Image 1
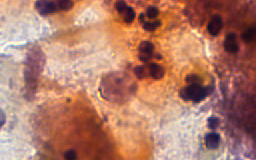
Papanicolaou-stained cervical smear at high power.
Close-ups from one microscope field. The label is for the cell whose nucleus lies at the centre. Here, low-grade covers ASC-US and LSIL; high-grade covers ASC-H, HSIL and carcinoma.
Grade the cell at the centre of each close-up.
Seen here: NILM.
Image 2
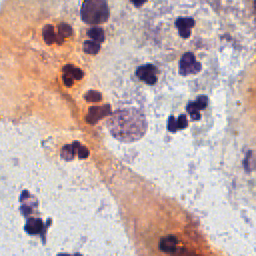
Seen here: NILM.
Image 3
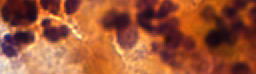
Seen here: NILM.
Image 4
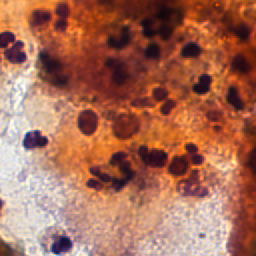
Read as NILM.